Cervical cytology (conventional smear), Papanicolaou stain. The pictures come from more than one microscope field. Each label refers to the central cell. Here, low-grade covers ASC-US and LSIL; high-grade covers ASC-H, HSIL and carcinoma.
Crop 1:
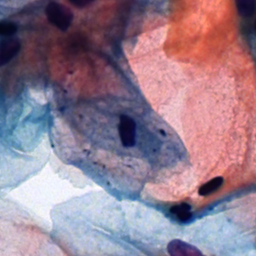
Classified as NILM.
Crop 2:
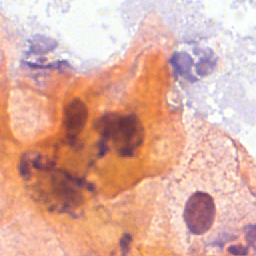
Read as NILM.
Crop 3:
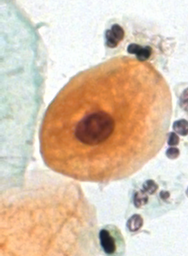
Seen here: NILM.
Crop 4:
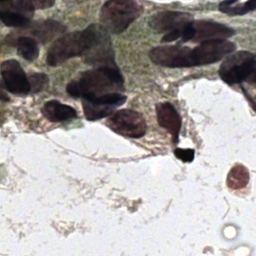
Read as high-grade (ASC-H or worse).
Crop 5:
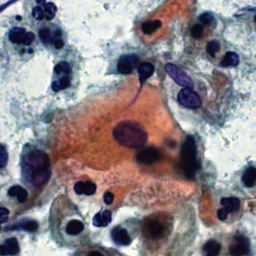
Read as NILM.
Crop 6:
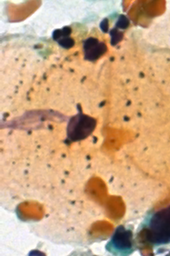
Read as NILM.
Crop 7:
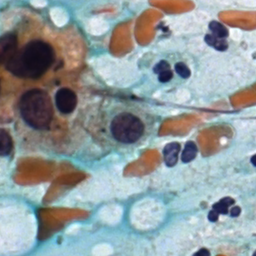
NILM.
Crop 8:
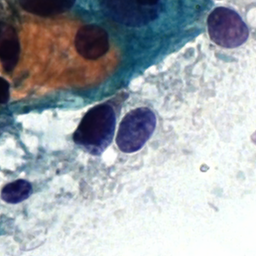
High-grade (ASC-H or worse).